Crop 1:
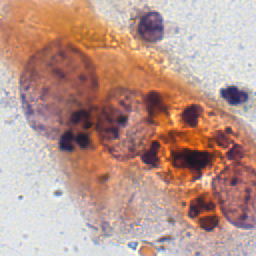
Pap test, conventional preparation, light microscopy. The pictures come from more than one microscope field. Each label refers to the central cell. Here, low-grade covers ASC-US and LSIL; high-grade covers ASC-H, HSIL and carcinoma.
Classified as atypical or low-grade squamous change (ASC-US or LSIL).
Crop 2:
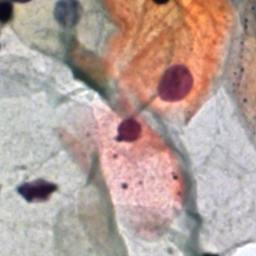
NILM.
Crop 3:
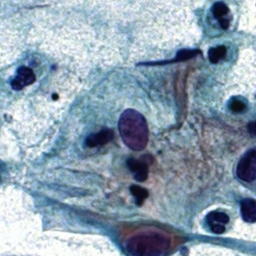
NILM.
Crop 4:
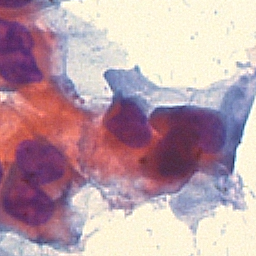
Interpretation: atypical or low-grade squamous change (ASC-US or LSIL).